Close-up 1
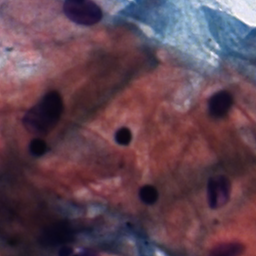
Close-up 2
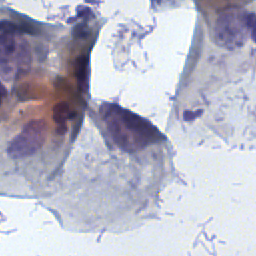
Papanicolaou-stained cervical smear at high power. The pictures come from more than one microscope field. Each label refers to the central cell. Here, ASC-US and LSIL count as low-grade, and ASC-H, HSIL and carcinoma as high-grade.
Close-up 1: NILM
Close-up 2: low-grade range, ASC-US to LSIL